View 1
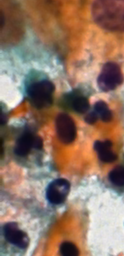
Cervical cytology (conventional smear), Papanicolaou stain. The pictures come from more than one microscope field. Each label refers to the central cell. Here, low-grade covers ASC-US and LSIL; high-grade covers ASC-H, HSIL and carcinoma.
Seen here: negative (NILM).
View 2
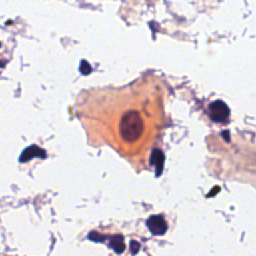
Interpretation: negative (NILM).
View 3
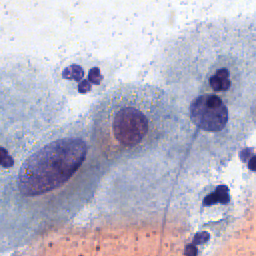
Negative (NILM).
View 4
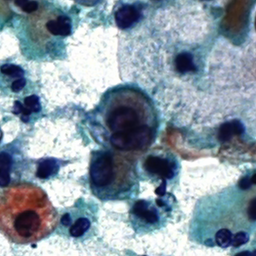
Interpretation: high-grade range, ASC-H to squamous cell carcinoma.
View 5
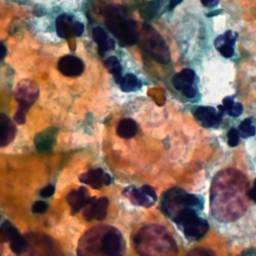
Read as low-grade (ASC-US or LSIL).
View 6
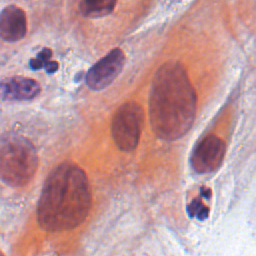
Classified as negative (NILM).
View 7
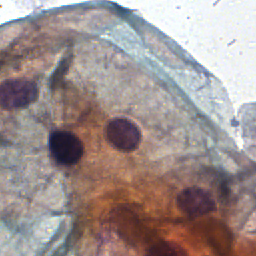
Negative (NILM).
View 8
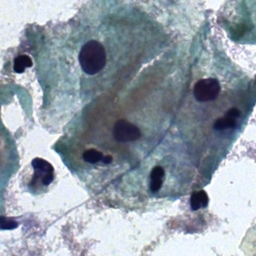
Classified as negative (NILM).